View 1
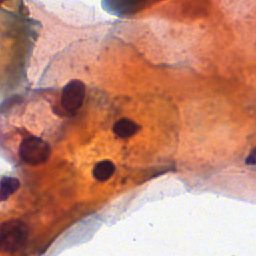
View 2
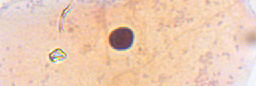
Papanicolaou-stained cervical smear at high power.
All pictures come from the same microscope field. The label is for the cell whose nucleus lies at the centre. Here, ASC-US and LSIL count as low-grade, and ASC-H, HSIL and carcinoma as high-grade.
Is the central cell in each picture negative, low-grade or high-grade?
View 1: negative (NILM)
View 2: negative (NILM)